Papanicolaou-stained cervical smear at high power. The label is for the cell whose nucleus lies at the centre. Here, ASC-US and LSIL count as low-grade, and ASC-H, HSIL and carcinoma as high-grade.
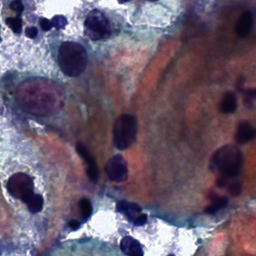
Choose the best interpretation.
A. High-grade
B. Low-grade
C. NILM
C. NILM